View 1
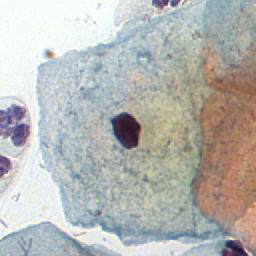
Papanicolaou-stained cervical smear at high power.
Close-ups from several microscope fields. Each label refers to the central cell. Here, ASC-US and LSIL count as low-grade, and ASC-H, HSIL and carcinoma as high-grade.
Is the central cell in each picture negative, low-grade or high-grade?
Classified as negative for intraepithelial lesion or malignancy (NILM).
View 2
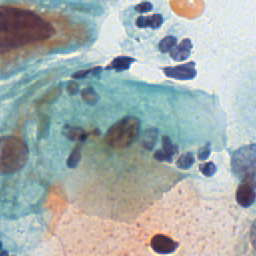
Read as negative for intraepithelial lesion or malignancy (NILM).
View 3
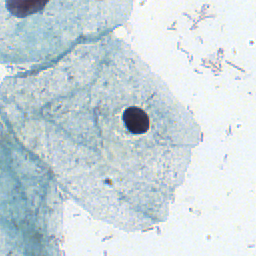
Read as negative for intraepithelial lesion or malignancy (NILM).
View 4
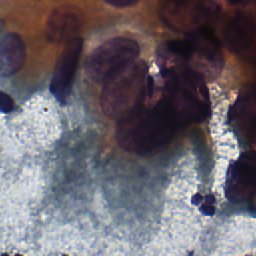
Read as high-grade.